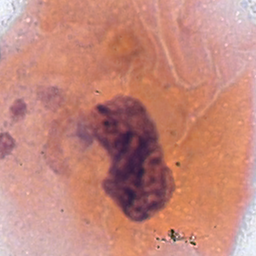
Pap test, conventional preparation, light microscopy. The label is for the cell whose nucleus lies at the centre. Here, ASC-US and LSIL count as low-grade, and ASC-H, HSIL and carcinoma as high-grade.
Seen here: low-grade (ASC-US or LSIL).